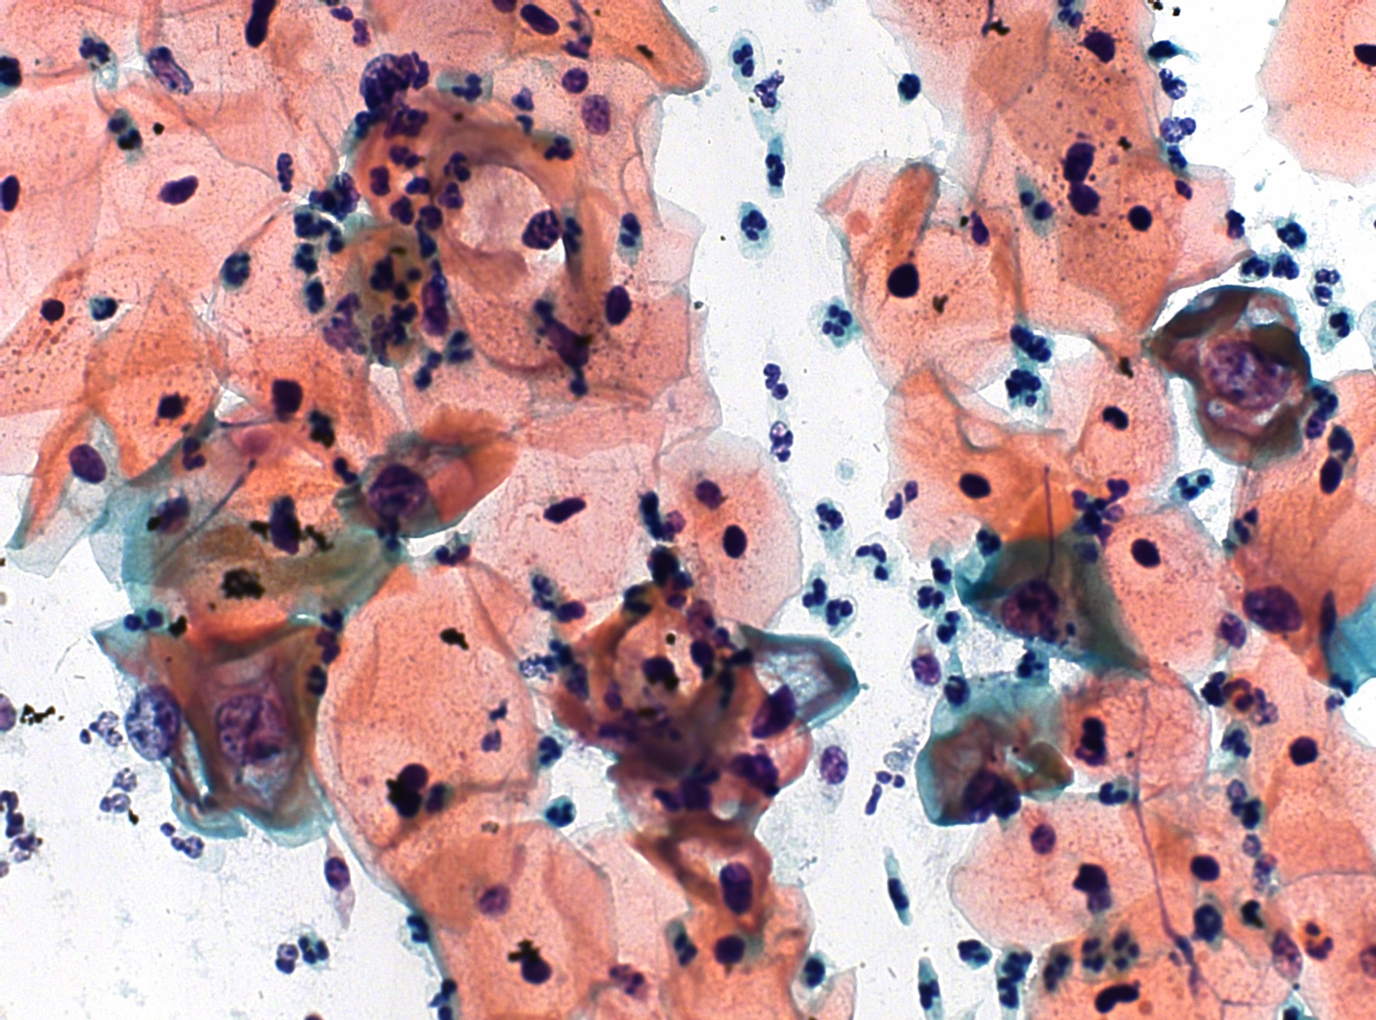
Pap test, conventional preparation, light microscopy.
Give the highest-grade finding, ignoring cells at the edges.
Atypical or low-grade squamous change (ASC-US or LSIL).
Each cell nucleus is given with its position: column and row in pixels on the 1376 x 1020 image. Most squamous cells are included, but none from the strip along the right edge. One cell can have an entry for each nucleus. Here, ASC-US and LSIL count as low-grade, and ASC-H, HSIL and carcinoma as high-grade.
NILM at column 260, row 14
NILM at column 545, row 20
NILM at column 1103, row 44
Low-grade at column 171, row 74
NILM at column 574, row 79
NILM at column 597, row 116
NILM at column 1082, row 154
NILM at column 178, row 189
NILM at column 10, row 193
NILM at column 1082, row 196
NILM at column 1140, row 214
Low-grade at column 547, row 225
NILM at column 902, row 279
NILM at column 614, row 302
NILM at column 55, row 304
NILM at column 435, row 315
Low-grade at column 1251, row 372
NILM at column 287, row 388
NILM at column 174, row 402
NILM at column 1118, row 421
NILM at column 87, row 462
NILM at column 974, row 479
NILM at column 708, row 491
Low-grade at column 399, row 493
NILM at column 565, row 509
NILM at column 175, row 511
NILM at column 733, row 539
NILM at column 1143, row 549
Low-grade at column 1275, row 607
Low-grade at column 1027, row 612
NILM at column 700, row 616
Low-grade at column 773, row 715
Low-grade at column 152, row 724
Low-grade at column 249, row 726
NILM at column 1094, row 728
Low-grade at column 759, row 772
NILM at column 413, row 774
Low-grade at column 982, row 790
Low-grade at column 693, row 796
NILM at column 1040, row 838
NILM at column 1202, row 868
Low-grade at column 741, row 888
NILM at column 494, row 901
NILM at column 732, row 947
NILM at column 532, row 966
NILM at column 1130, row 991
NILM at column 1102, row 996